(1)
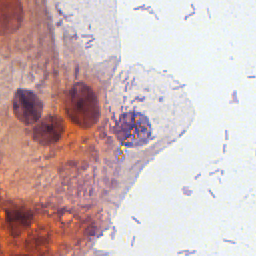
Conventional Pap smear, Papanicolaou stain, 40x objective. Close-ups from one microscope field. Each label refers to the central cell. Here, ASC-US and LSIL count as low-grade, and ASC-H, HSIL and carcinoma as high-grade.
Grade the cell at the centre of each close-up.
Negative (NILM).
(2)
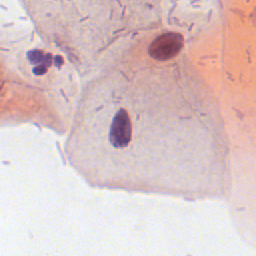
Read as negative (NILM).
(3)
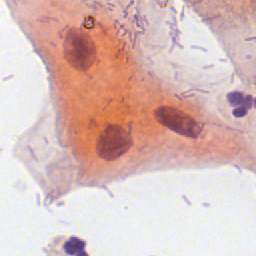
Interpretation: negative (NILM).
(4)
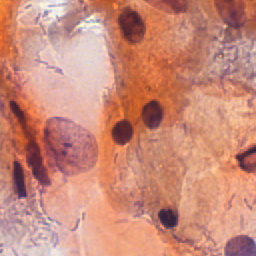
Interpretation: negative (NILM).
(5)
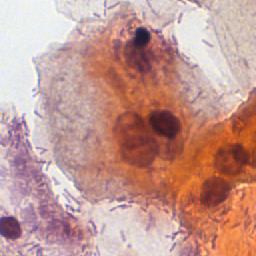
Negative (NILM).
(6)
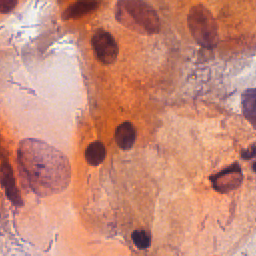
Interpretation: negative (NILM).